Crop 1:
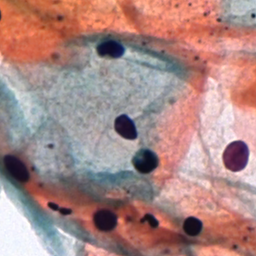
Conventional Pap smear, Papanicolaou stain, 40x objective.
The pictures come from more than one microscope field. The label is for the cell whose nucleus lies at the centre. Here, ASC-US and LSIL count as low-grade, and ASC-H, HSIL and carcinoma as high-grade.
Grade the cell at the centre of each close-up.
Interpretation: negative for intraepithelial lesion or malignancy (NILM).
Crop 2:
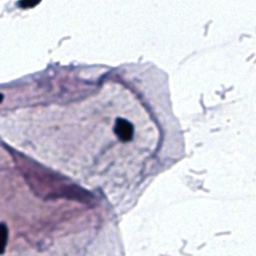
Seen here: negative for intraepithelial lesion or malignancy (NILM).
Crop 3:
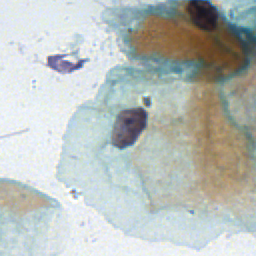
Seen here: negative for intraepithelial lesion or malignancy (NILM).
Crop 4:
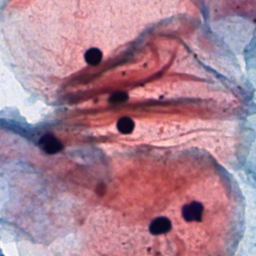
Negative for intraepithelial lesion or malignancy (NILM).
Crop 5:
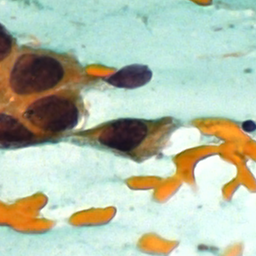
Interpretation: high-grade (ASC-H or worse).
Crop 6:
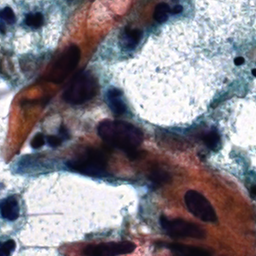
High-grade (ASC-H or worse).
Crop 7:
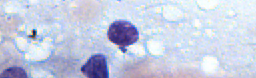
Interpretation: negative for intraepithelial lesion or malignancy (NILM).
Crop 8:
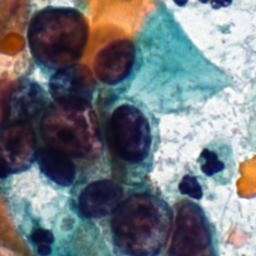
Seen here: high-grade (ASC-H or worse).